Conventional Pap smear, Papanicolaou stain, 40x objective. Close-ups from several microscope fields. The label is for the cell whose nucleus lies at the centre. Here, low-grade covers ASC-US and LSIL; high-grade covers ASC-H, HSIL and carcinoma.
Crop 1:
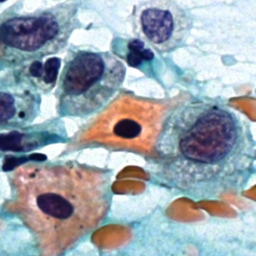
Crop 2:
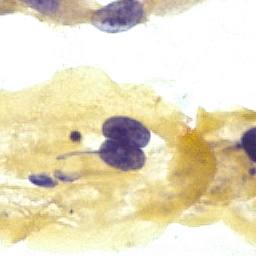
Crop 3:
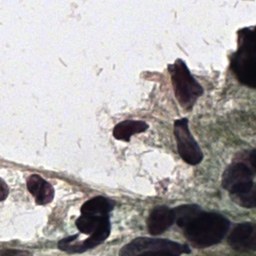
Crop 1: low-grade
Crop 2: low-grade
Crop 3: high-grade (ASC-H or worse)